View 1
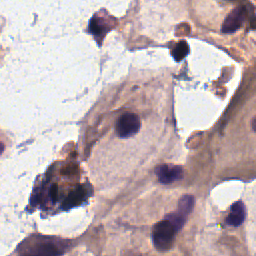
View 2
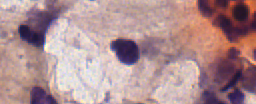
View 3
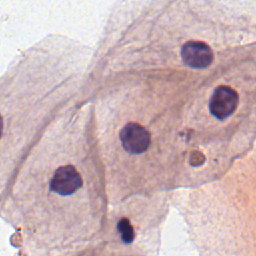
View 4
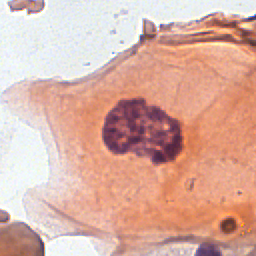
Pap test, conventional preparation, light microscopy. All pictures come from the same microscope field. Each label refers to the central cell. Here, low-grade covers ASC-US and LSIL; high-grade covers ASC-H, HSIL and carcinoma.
{"view_1": "NILM", "view_2": "NILM", "view_3": "NILM", "view_4": "low-grade"}